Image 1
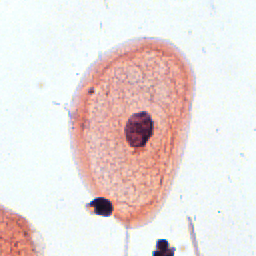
Papanicolaou-stained cervical smear at high power.
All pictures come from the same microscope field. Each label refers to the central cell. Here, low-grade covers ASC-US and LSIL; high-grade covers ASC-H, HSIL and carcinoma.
Interpretation: negative (NILM).
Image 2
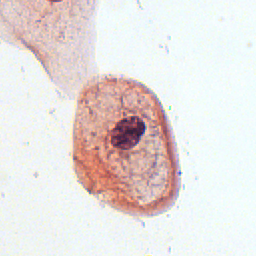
Read as negative (NILM).
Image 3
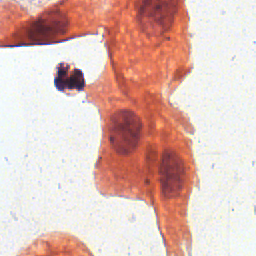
Classified as low-grade range, ASC-US to LSIL.
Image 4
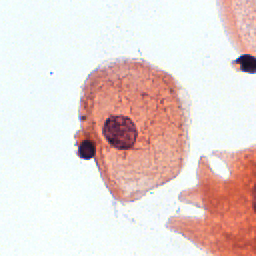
Interpretation: negative (NILM).
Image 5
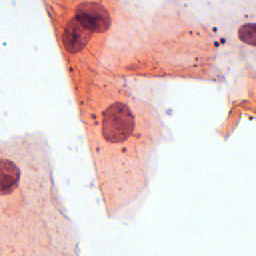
Read as negative (NILM).